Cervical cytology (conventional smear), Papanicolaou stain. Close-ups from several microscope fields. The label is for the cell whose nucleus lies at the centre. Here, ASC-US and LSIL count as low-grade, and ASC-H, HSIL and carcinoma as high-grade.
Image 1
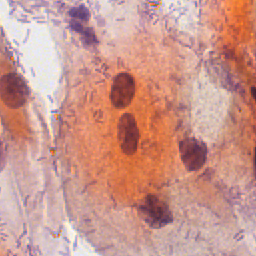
Negative for intraepithelial lesion or malignancy (NILM).
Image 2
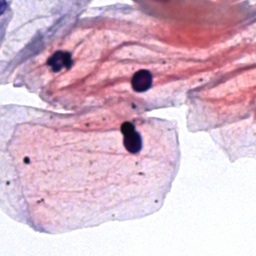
Negative for intraepithelial lesion or malignancy (NILM).
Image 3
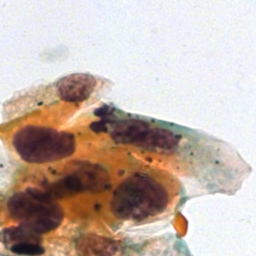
Read as high-grade squamous abnormality (ASC-H, HSIL or carcinoma).